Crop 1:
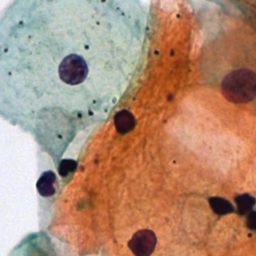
Papanicolaou-stained cervical smear at high power.
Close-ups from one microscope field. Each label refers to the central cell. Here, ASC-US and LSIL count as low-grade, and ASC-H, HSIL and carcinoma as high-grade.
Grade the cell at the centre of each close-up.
Seen here: NILM.
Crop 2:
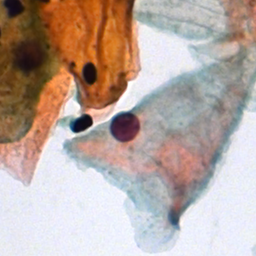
Classified as NILM.
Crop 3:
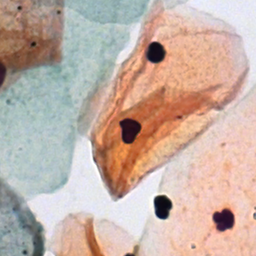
NILM.
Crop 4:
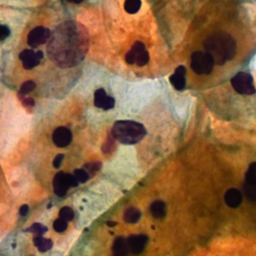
NILM.
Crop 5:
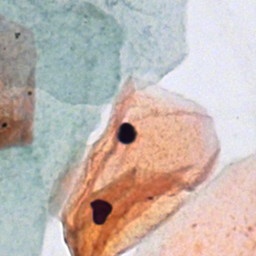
Read as NILM.